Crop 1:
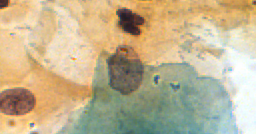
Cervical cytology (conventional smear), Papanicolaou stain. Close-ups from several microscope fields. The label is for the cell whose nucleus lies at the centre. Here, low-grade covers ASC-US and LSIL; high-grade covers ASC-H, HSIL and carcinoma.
NILM.
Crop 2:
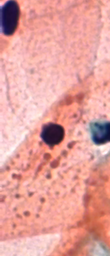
Seen here: NILM.
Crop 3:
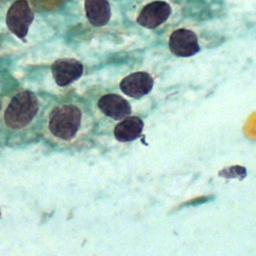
Interpretation: NILM.
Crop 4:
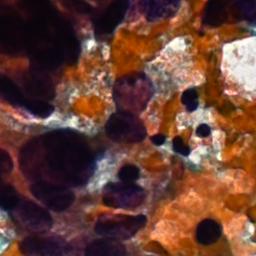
Interpretation: high-grade.
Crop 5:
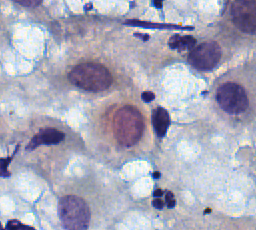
Seen here: NILM.